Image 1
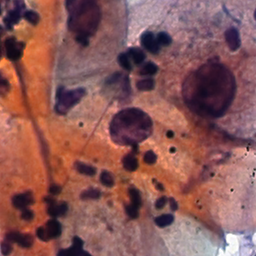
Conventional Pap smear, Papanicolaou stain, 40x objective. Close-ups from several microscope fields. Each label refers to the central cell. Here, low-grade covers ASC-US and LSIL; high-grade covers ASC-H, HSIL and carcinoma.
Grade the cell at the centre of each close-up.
Read as low-grade.
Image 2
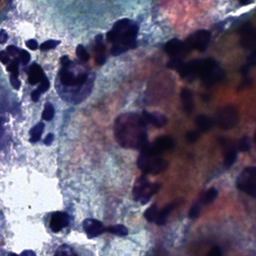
Negative for intraepithelial lesion or malignancy (NILM).
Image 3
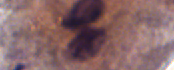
Read as negative for intraepithelial lesion or malignancy (NILM).
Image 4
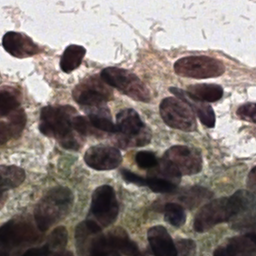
Interpretation: high-grade (ASC-H or worse).
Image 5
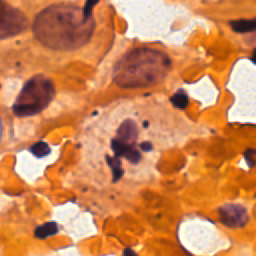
Interpretation: negative for intraepithelial lesion or malignancy (NILM).